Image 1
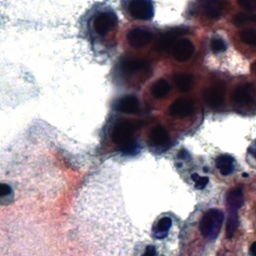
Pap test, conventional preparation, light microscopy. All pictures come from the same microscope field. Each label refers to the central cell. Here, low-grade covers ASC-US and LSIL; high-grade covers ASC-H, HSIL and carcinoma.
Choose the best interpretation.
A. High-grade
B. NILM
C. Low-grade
A. High-grade
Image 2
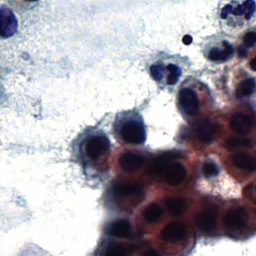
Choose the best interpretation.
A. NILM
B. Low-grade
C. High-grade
C. High-grade
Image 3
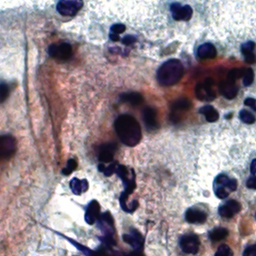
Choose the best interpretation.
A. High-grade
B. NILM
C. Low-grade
C. Low-grade